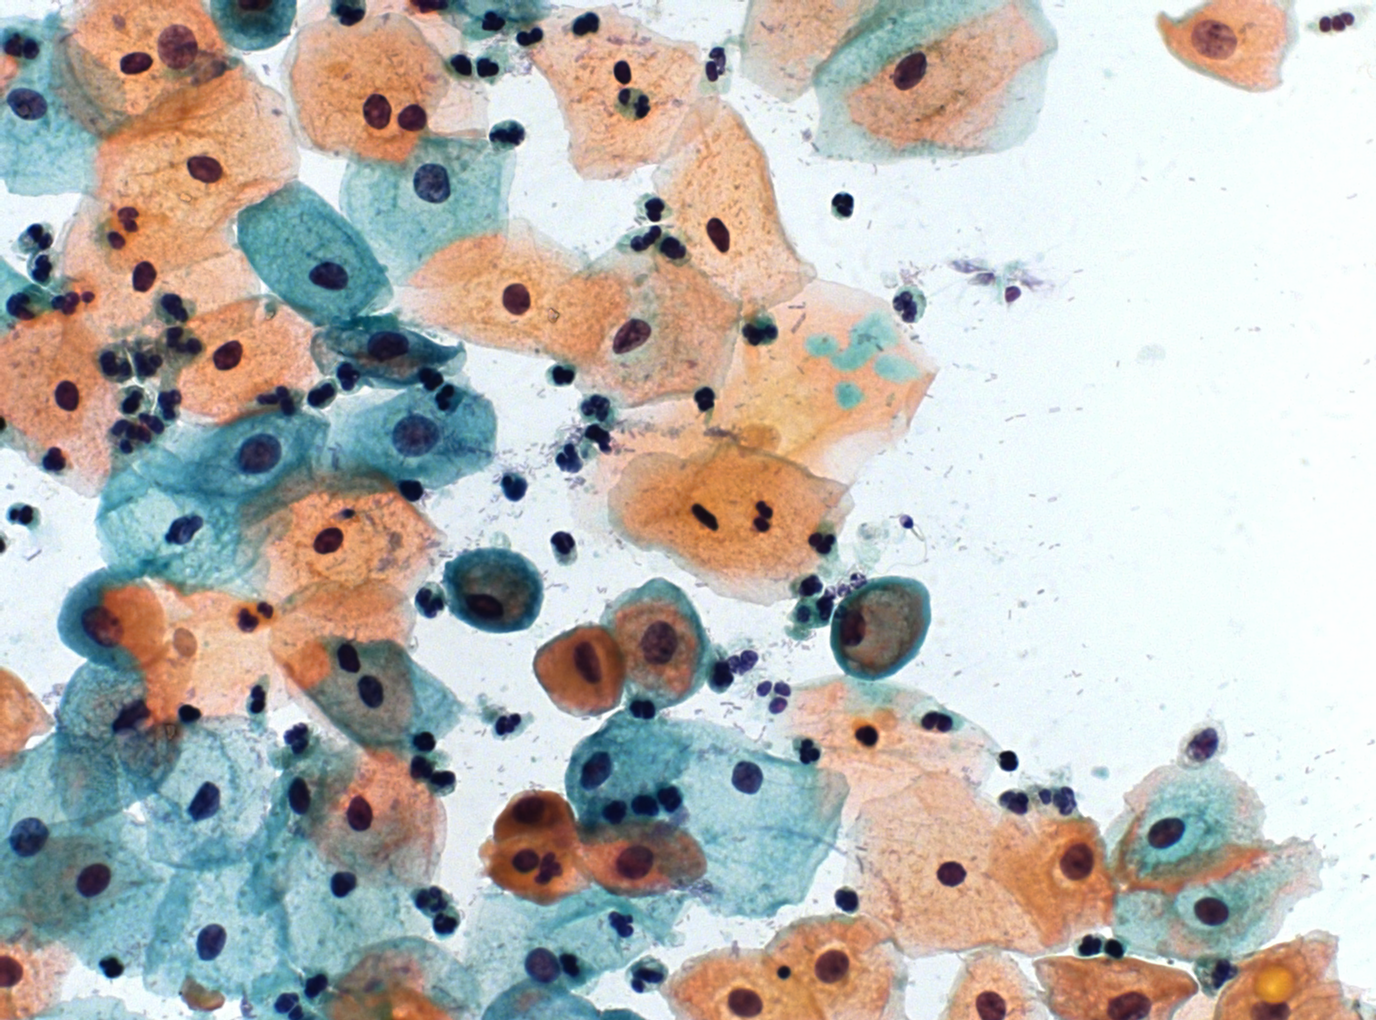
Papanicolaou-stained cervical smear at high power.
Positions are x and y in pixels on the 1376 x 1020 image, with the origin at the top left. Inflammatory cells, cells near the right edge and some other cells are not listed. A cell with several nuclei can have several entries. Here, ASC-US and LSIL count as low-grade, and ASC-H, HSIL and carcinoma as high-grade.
Negative (NILM): x=1214, y=36; x=177, y=43; x=138, y=60; x=622, y=68; x=912, y=71; x=27, y=103; x=376, y=108; x=414, y=118; x=207, y=163; x=432, y=188; x=719, y=228; x=147, y=270; x=323, y=278; x=518, y=294; x=640, y=334; x=389, y=350; x=230, y=351; x=68, y=392; x=419, y=432; x=259, y=452; x=708, y=521; x=186, y=525; x=328, y=540; x=485, y=604; x=859, y=627; x=106, y=628; x=662, y=639; x=351, y=660; x=588, y=661; x=372, y=691; x=126, y=717; x=862, y=736; x=599, y=771; x=751, y=775; x=299, y=795; x=207, y=803; x=356, y=808; x=532, y=815; x=28, y=832; x=1167, y=834; x=1079, y=864; x=638, y=866; x=92, y=873; x=948, y=875; x=344, y=883; x=1207, y=904; x=210, y=946; x=543, y=960; x=835, y=966; x=747, y=1002; x=1133, y=1006; x=994, y=1008
Listed nuclei by grade: 52 NILM.
Most severe finding listed: NILM.